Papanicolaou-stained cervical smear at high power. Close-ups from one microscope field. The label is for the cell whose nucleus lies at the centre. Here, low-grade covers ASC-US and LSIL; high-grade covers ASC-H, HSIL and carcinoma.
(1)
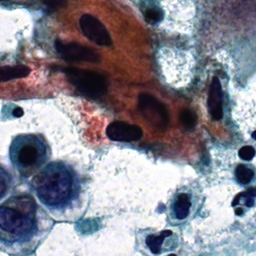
Grade: high-grade squamous abnormality (ASC-H, HSIL or carcinoma)
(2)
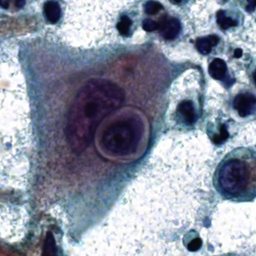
Grade: high-grade squamous abnormality (ASC-H, HSIL or carcinoma)